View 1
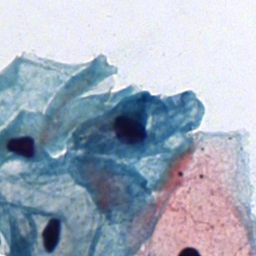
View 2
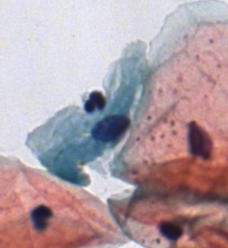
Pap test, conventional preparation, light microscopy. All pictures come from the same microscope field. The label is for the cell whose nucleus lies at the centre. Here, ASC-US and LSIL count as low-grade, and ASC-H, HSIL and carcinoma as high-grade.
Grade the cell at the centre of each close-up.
View 1: negative for intraepithelial lesion or malignancy (NILM)
View 2: negative for intraepithelial lesion or malignancy (NILM)